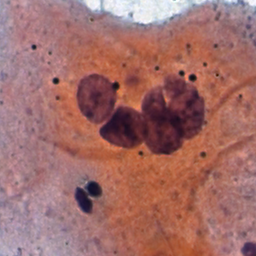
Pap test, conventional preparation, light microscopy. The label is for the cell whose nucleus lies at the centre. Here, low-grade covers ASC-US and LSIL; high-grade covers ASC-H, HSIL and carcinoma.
Grade: low-grade range, ASC-US to LSIL